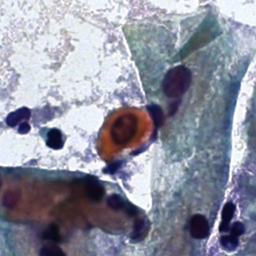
Papanicolaou-stained cervical smear at high power.
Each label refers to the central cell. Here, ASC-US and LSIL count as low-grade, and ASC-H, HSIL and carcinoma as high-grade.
Seen here: NILM.